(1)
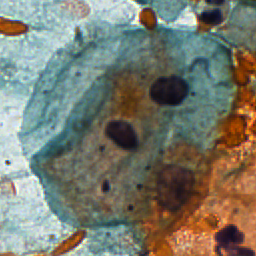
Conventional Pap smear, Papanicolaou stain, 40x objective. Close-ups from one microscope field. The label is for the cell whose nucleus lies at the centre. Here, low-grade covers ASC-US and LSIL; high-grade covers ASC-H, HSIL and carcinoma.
{"grade": "NILM"}
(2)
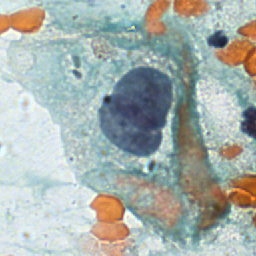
{"grade": "low-grade"}
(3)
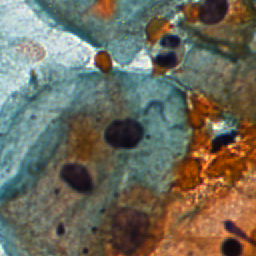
{"grade": "NILM"}